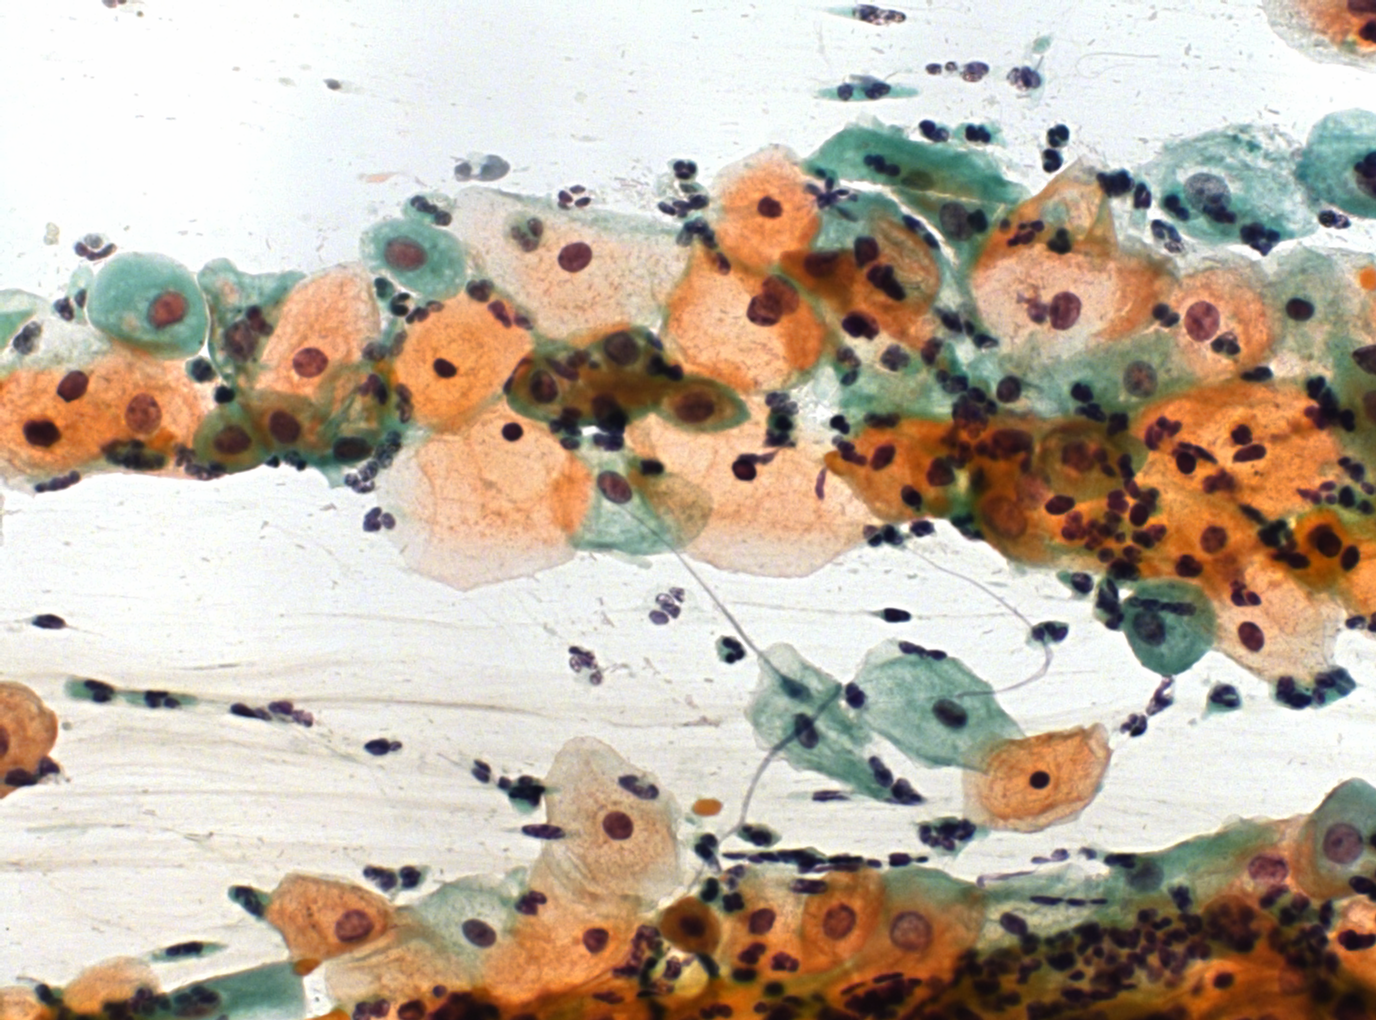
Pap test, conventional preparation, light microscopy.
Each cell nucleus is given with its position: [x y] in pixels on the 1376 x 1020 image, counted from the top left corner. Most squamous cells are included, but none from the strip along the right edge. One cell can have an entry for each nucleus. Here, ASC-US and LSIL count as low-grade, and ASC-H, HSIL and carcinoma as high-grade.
Negative (NILM): [1206 192]; [764 206]; [956 216]; [408 248]; [864 252]; [572 256]; [784 294]; [158 308]; [1064 310]; [762 312]; [1202 316]; [622 342]; [314 364]; [442 366]; [1142 370]; [1014 380]; [74 382]; [546 384]; [692 402]; [616 406]; [144 418]; [280 428]; [43 432]; [510 432]; [232 442]; [352 448]; [876 454]; [1083 455]; [1186 460]; [744 470]; [1035 488]; [618 490]; [1005 516]; [1208 542]; [1148 620]; [944 708]; [806 728]; [1042 778]; [616 822]; [834 918]; [762 922]; [692 924]; [356 926]; [908 930]; [478 934]; [596 938]
Listed nuclei by grade: 46 NILM.
Most severe finding listed: negative for intraepithelial lesion or malignancy (NILM).